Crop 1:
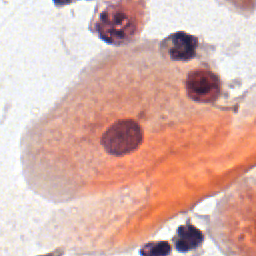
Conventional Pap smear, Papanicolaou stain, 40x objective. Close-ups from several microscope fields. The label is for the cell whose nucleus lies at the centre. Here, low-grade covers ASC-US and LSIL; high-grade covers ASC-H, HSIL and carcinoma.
Read as negative for intraepithelial lesion or malignancy (NILM).
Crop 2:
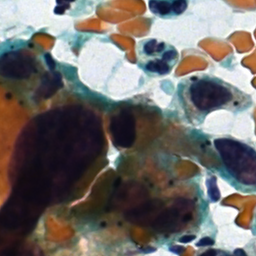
Seen here: high-grade.
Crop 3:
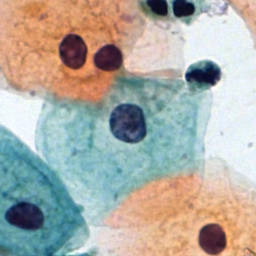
Seen here: negative for intraepithelial lesion or malignancy (NILM).
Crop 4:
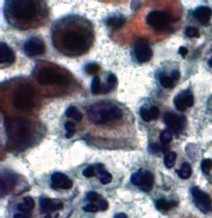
Interpretation: high-grade.
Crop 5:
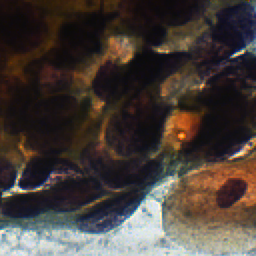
Classified as high-grade.
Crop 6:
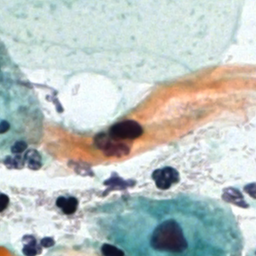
Seen here: negative for intraepithelial lesion or malignancy (NILM).
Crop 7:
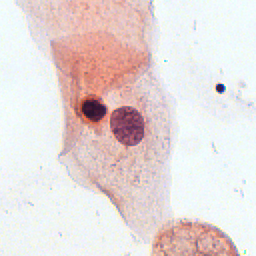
Negative for intraepithelial lesion or malignancy (NILM).
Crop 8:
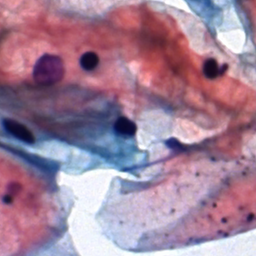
Seen here: negative for intraepithelial lesion or malignancy (NILM).